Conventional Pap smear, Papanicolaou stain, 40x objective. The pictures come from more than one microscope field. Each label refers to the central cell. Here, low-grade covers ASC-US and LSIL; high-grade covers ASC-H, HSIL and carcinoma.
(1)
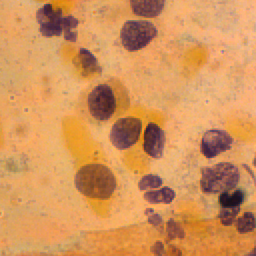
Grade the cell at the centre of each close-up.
Seen here: negative (NILM).
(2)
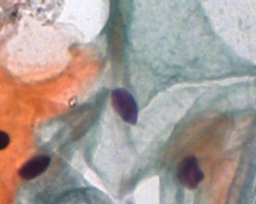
Read as negative (NILM).
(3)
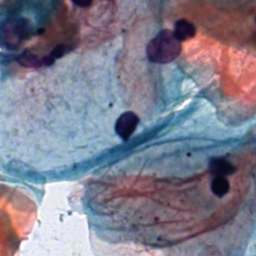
Read as negative (NILM).